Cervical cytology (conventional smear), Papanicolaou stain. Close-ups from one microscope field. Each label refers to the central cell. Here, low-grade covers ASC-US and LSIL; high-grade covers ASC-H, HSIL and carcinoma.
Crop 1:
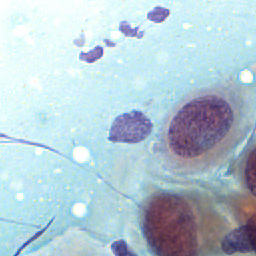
Interpretation: negative (NILM).
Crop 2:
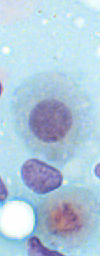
Seen here: negative (NILM).
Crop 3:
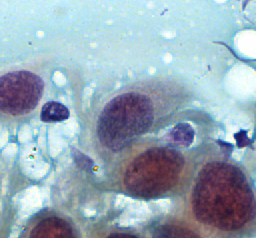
Interpretation: high-grade squamous abnormality (ASC-H, HSIL or carcinoma).